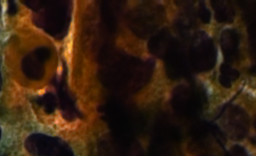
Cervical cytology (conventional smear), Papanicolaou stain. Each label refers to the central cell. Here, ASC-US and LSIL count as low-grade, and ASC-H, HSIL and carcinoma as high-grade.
{"grade": "high-grade"}